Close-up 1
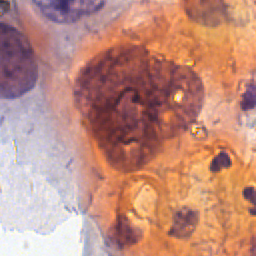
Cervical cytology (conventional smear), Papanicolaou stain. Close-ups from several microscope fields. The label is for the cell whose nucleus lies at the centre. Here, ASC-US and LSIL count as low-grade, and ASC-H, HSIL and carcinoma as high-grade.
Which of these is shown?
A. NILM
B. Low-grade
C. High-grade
B. Low-grade
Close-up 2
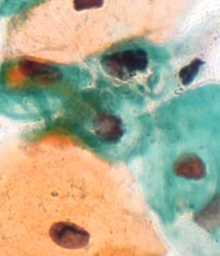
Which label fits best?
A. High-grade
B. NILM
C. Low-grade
B. NILM